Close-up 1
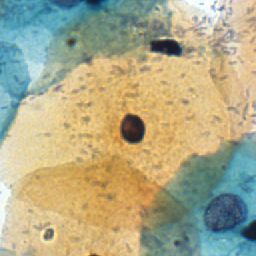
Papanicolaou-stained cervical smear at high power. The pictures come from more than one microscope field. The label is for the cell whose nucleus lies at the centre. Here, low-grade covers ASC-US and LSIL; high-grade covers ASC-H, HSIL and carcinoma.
Classified as negative for intraepithelial lesion or malignancy (NILM).
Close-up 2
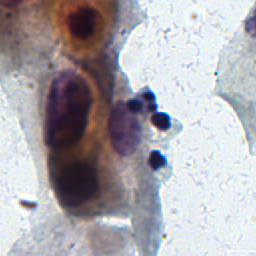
Classified as atypical or low-grade squamous change (ASC-US or LSIL).
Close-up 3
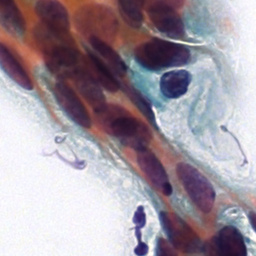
Classified as high-grade (ASC-H or worse).